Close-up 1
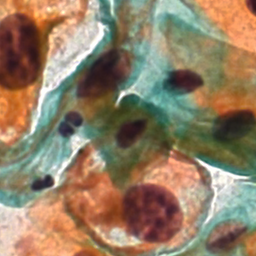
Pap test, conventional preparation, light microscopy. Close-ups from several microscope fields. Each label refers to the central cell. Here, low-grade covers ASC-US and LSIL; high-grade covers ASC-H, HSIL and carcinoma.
Grade: negative (NILM)
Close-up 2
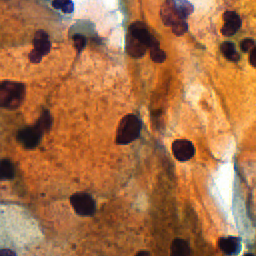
Grade: negative (NILM)